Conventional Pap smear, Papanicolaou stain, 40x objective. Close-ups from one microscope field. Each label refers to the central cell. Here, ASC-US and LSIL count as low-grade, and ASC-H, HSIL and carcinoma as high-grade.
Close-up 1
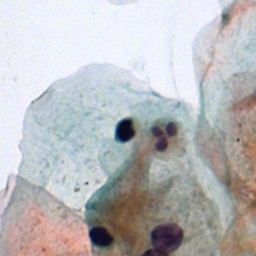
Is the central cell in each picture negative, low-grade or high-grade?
Classified as negative for intraepithelial lesion or malignancy (NILM).
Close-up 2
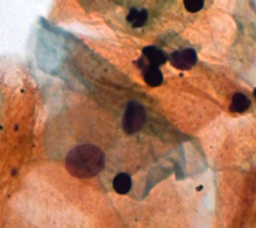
Seen here: negative for intraepithelial lesion or malignancy (NILM).
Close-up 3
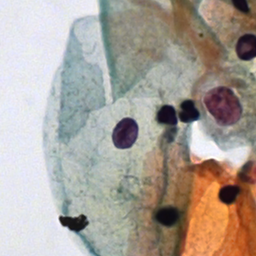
Seen here: negative for intraepithelial lesion or malignancy (NILM).
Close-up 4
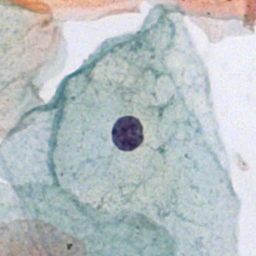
Negative for intraepithelial lesion or malignancy (NILM).
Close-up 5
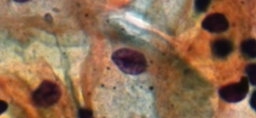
Read as negative for intraepithelial lesion or malignancy (NILM).